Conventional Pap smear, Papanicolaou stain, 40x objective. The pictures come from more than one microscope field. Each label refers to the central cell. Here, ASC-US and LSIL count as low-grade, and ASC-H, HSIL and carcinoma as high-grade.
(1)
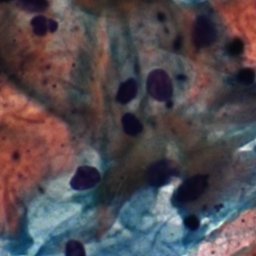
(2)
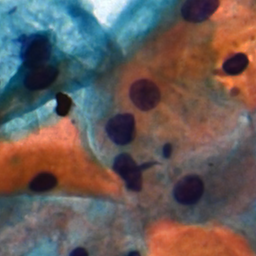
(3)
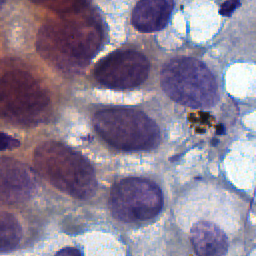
Image 1: negative (NILM)
Image 2: negative (NILM)
Image 3: high-grade squamous abnormality (ASC-H, HSIL or carcinoma)